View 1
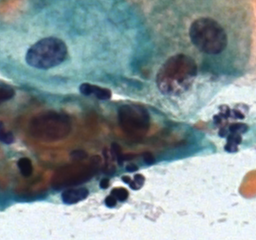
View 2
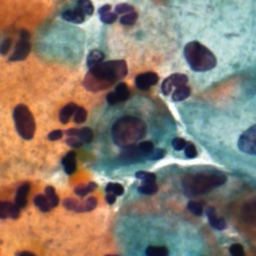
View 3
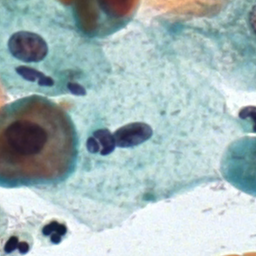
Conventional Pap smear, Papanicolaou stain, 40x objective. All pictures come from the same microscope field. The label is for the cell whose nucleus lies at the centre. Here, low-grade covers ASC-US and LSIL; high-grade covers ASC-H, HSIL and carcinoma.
View 1: NILM
View 2: NILM
View 3: NILM